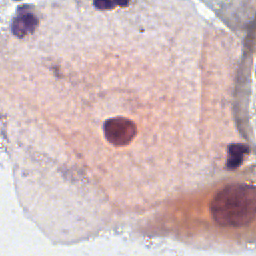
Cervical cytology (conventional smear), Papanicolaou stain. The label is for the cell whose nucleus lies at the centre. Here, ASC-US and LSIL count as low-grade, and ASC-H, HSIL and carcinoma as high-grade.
{"grade": "NILM"}